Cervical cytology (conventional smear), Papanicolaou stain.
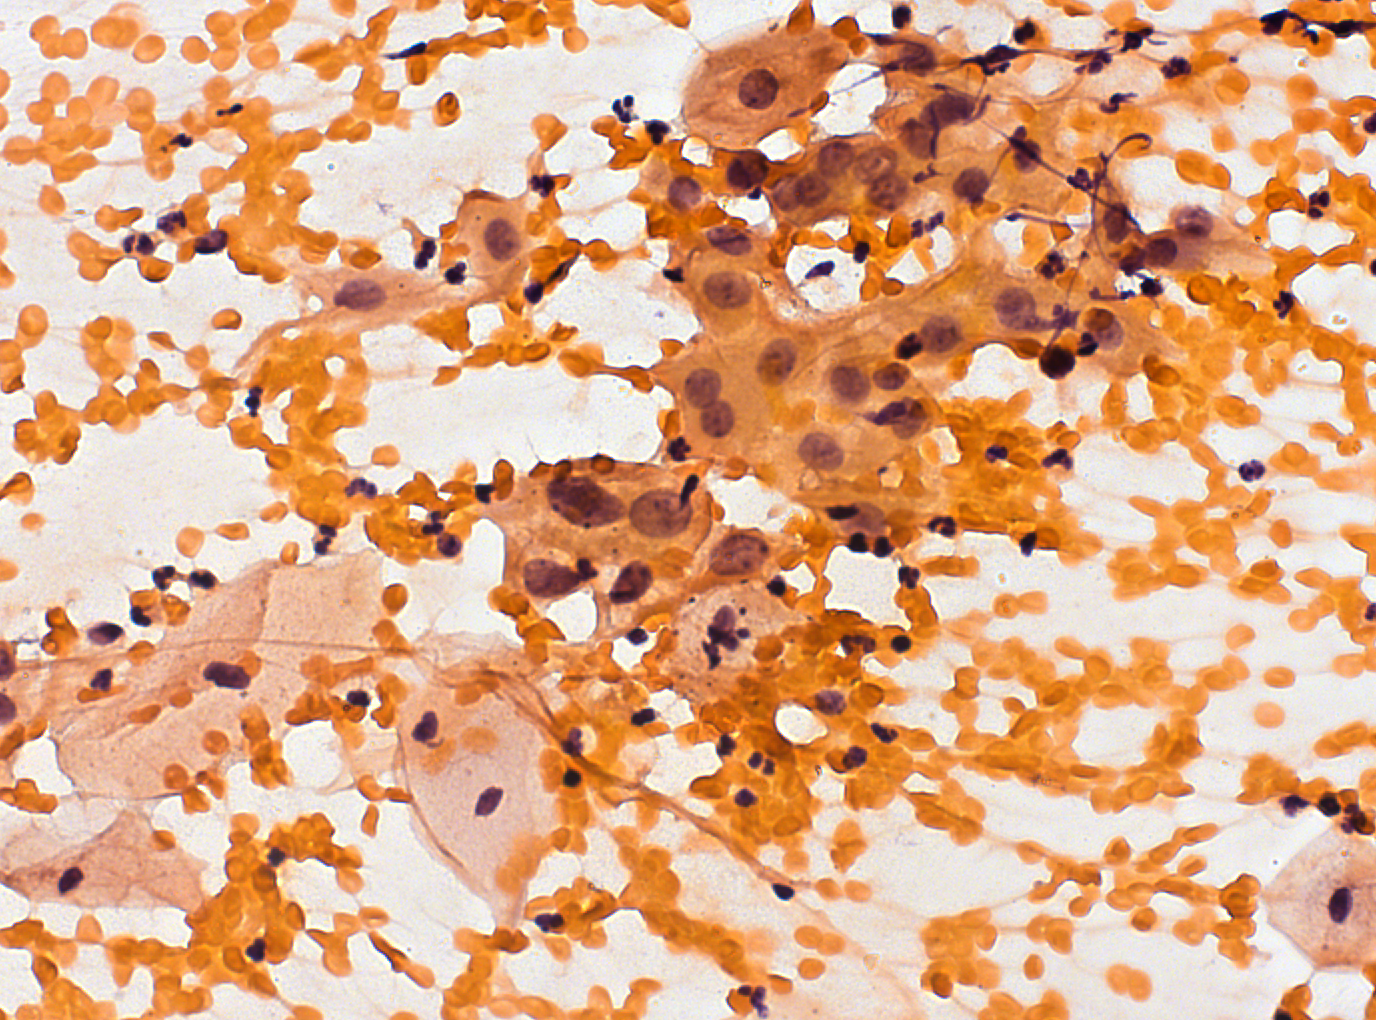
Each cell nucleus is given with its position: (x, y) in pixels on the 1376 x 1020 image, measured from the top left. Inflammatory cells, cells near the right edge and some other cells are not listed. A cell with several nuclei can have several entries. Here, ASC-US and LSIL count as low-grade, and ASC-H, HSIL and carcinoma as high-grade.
1. NILM: (920, 45)
2. NILM: (767, 92)
3. NILM: (937, 109)
4. NILM: (925, 125)
5. NILM: (1044, 155)
6. NILM: (824, 157)
7. NILM: (883, 162)
8. NILM: (740, 167)
9. NILM: (982, 175)
10. NILM: (685, 182)
11. NILM: (888, 183)
12. NILM: (805, 184)
13. NILM: (780, 185)
14. NILM: (1123, 210)
15. NILM: (1187, 223)
16. NILM: (512, 235)
17. NILM: (739, 238)
18. NILM: (1154, 242)
19. NILM: (733, 290)
20. NILM: (364, 293)
21. NILM: (1010, 313)
22. NILM: (1112, 322)
23. NILM: (928, 337)
24. NILM: (760, 349)
25. NILM: (907, 365)
26. NILM: (847, 385)
27. NILM: (697, 397)
28. NILM: (897, 414)
29. NILM: (722, 418)
30. NILM: (828, 445)
31. Low-grade: (590, 504)
32. Low-grade: (665, 509)
33. NILM: (868, 520)
34. Low-grade: (742, 546)
35. Low-grade: (629, 579)
36. Low-grade: (534, 581)
37. NILM: (725, 615)
38. NILM: (230, 670)
39. NILM: (428, 729)
40. NILM: (480, 802)
41. NILM: (62, 886)
Most severe finding listed: low-grade (ASC-US or LSIL).